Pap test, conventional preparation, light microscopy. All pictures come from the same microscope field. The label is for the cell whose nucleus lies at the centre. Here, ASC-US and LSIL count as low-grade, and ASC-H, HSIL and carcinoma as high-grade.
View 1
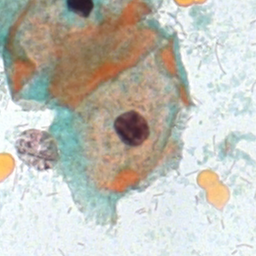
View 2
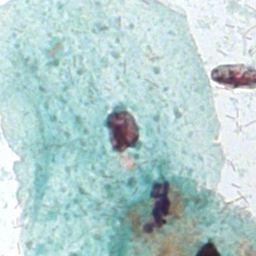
View 1: negative for intraepithelial lesion or malignancy (NILM)
View 2: negative for intraepithelial lesion or malignancy (NILM)